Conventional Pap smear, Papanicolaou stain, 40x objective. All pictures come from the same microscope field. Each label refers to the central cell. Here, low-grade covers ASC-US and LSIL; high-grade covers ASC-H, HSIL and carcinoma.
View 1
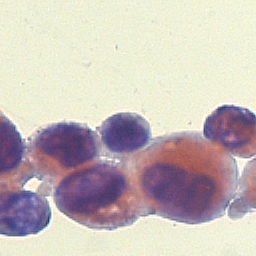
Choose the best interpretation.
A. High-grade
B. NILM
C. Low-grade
A. High-grade
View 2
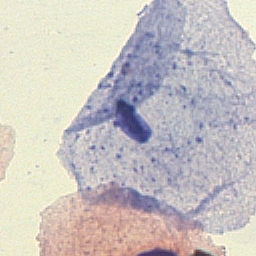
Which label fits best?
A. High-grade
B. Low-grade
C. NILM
C. NILM